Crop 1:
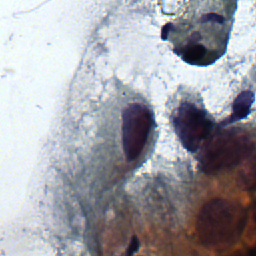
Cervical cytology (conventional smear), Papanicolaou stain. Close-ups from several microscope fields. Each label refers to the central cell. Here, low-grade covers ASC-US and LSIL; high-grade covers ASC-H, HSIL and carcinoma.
Interpretation: atypical or low-grade squamous change (ASC-US or LSIL).
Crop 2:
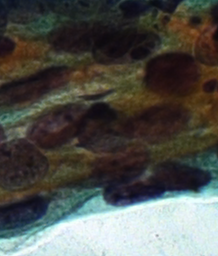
High-grade range, ASC-H to squamous cell carcinoma.